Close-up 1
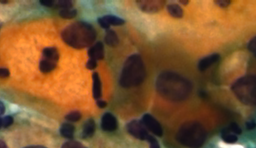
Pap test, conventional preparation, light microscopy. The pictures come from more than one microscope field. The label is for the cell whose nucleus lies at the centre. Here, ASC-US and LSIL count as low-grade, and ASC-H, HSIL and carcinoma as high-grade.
Grade: NILM
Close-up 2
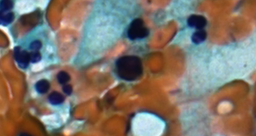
Grade: NILM
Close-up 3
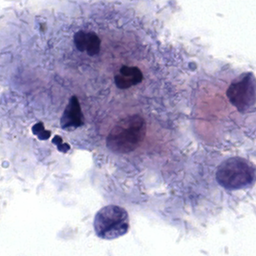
Grade: NILM